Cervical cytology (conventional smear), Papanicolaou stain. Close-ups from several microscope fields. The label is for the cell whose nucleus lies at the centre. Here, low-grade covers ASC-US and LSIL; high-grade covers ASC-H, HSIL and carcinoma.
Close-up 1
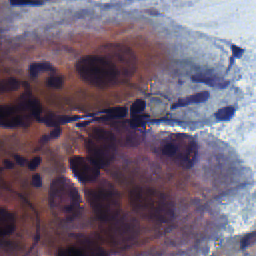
{"grade": "NILM"}
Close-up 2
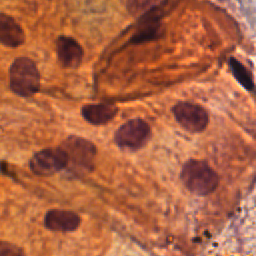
{"grade": "NILM"}
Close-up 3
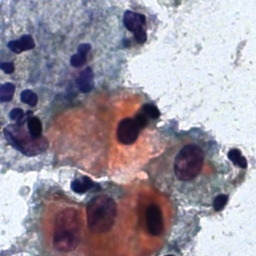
{"grade": "NILM"}
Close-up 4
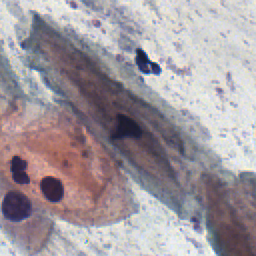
{"grade": "NILM"}
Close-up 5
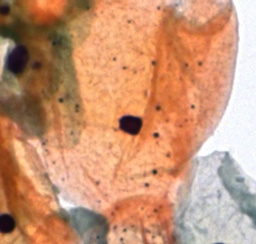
{"grade": "NILM"}
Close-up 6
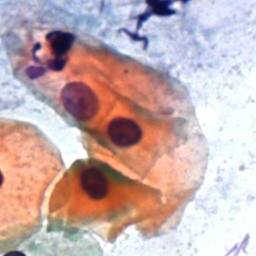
{"grade": "NILM"}
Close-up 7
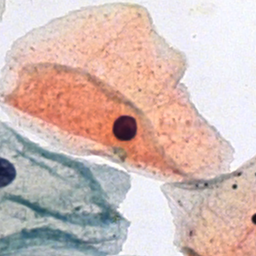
{"grade": "NILM"}
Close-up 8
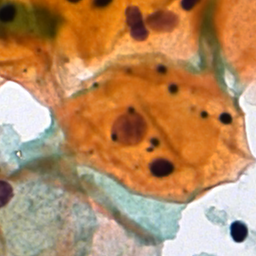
{"grade": "NILM"}